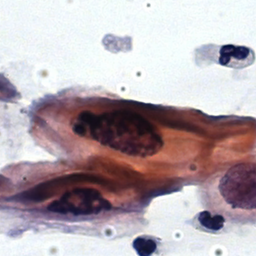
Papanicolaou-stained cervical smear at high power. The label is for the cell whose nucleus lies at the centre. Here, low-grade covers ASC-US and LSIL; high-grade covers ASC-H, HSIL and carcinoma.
Low-grade.